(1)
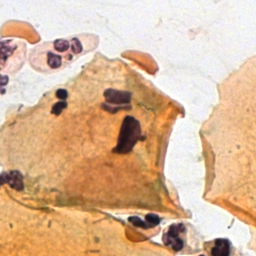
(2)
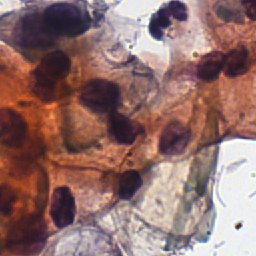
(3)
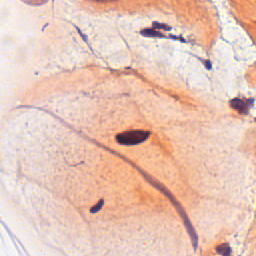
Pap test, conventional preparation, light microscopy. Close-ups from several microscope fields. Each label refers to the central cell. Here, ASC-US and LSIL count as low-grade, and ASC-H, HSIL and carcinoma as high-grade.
Image 1: negative for intraepithelial lesion or malignancy (NILM)
Image 2: atypical or low-grade squamous change (ASC-US or LSIL)
Image 3: negative for intraepithelial lesion or malignancy (NILM)